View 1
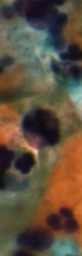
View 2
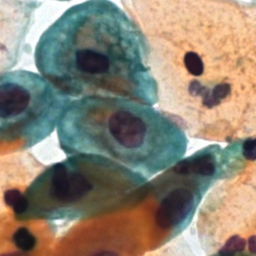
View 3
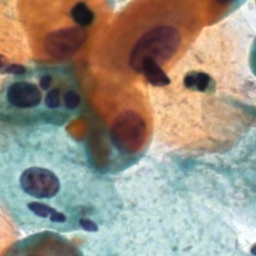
Cervical cytology (conventional smear), Papanicolaou stain.
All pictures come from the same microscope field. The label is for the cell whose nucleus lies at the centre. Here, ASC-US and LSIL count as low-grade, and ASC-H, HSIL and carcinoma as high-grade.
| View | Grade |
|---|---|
| 1 | NILM |
| 2 | NILM |
| 3 | NILM |